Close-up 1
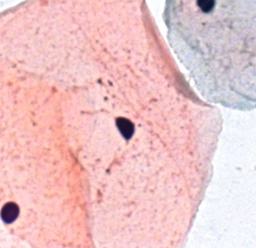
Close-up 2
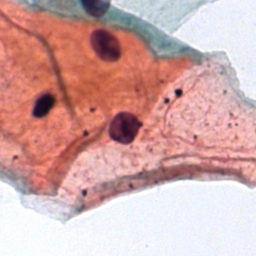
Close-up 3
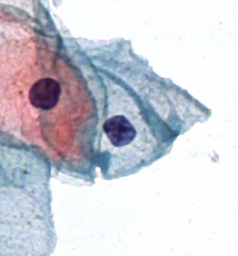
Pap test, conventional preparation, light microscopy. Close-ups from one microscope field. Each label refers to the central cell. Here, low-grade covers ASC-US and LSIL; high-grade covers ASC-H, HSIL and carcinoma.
{"close-up_1": "NILM", "close-up_2": "NILM", "close-up_3": "NILM"}